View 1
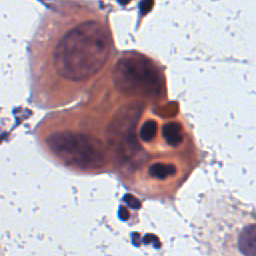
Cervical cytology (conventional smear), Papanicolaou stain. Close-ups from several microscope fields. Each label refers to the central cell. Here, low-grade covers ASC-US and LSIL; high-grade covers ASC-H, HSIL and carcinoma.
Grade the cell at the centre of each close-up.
Seen here: high-grade squamous abnormality (ASC-H, HSIL or carcinoma).
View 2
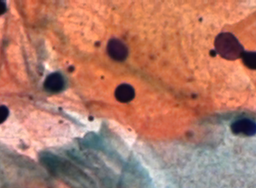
Classified as negative for intraepithelial lesion or malignancy (NILM).
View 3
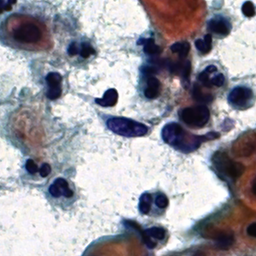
Seen here: high-grade squamous abnormality (ASC-H, HSIL or carcinoma).
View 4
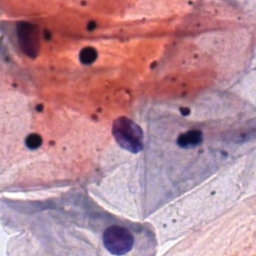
Read as negative for intraepithelial lesion or malignancy (NILM).
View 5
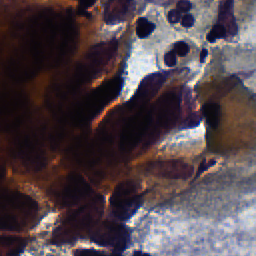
High-grade squamous abnormality (ASC-H, HSIL or carcinoma).